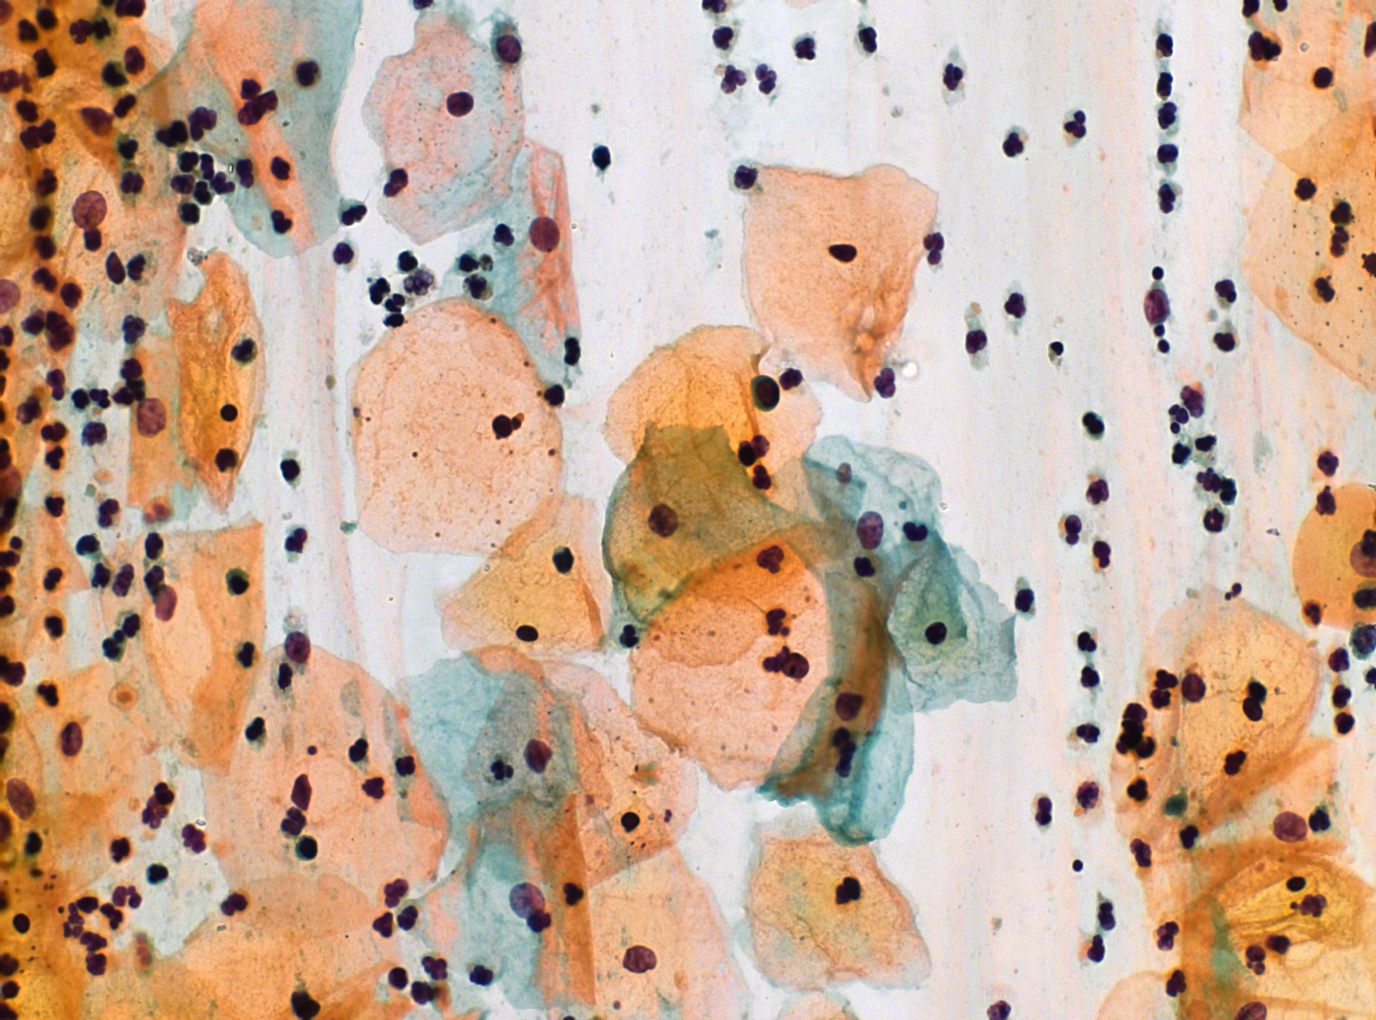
Conventional Pap smear, Papanicolaou stain, 40x objective.
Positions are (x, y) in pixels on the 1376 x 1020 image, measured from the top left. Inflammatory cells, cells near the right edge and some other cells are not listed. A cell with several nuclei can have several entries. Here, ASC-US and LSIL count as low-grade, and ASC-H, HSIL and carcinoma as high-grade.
Negative (NILM): (460, 105); (255, 113); (97, 122); (93, 200); (550, 235); (847, 255); (235, 412); (509, 419); (157, 424); (663, 518); (869, 520); (164, 602); (942, 627); (529, 635); (799, 657); (1190, 679); (847, 706); (74, 737); (537, 750); (305, 789); (20, 794); (634, 819); (848, 889); (533, 904); (633, 957); (1251, 1015)
Highest grade among these cells: NILM.